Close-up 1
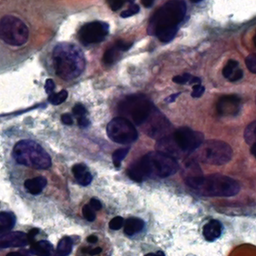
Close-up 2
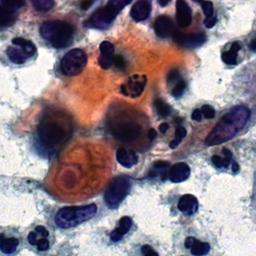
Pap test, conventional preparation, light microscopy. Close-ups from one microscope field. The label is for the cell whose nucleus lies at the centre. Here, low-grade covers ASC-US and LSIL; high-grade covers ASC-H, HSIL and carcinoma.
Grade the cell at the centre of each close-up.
Close-up 1: high-grade squamous abnormality (ASC-H, HSIL or carcinoma)
Close-up 2: high-grade squamous abnormality (ASC-H, HSIL or carcinoma)